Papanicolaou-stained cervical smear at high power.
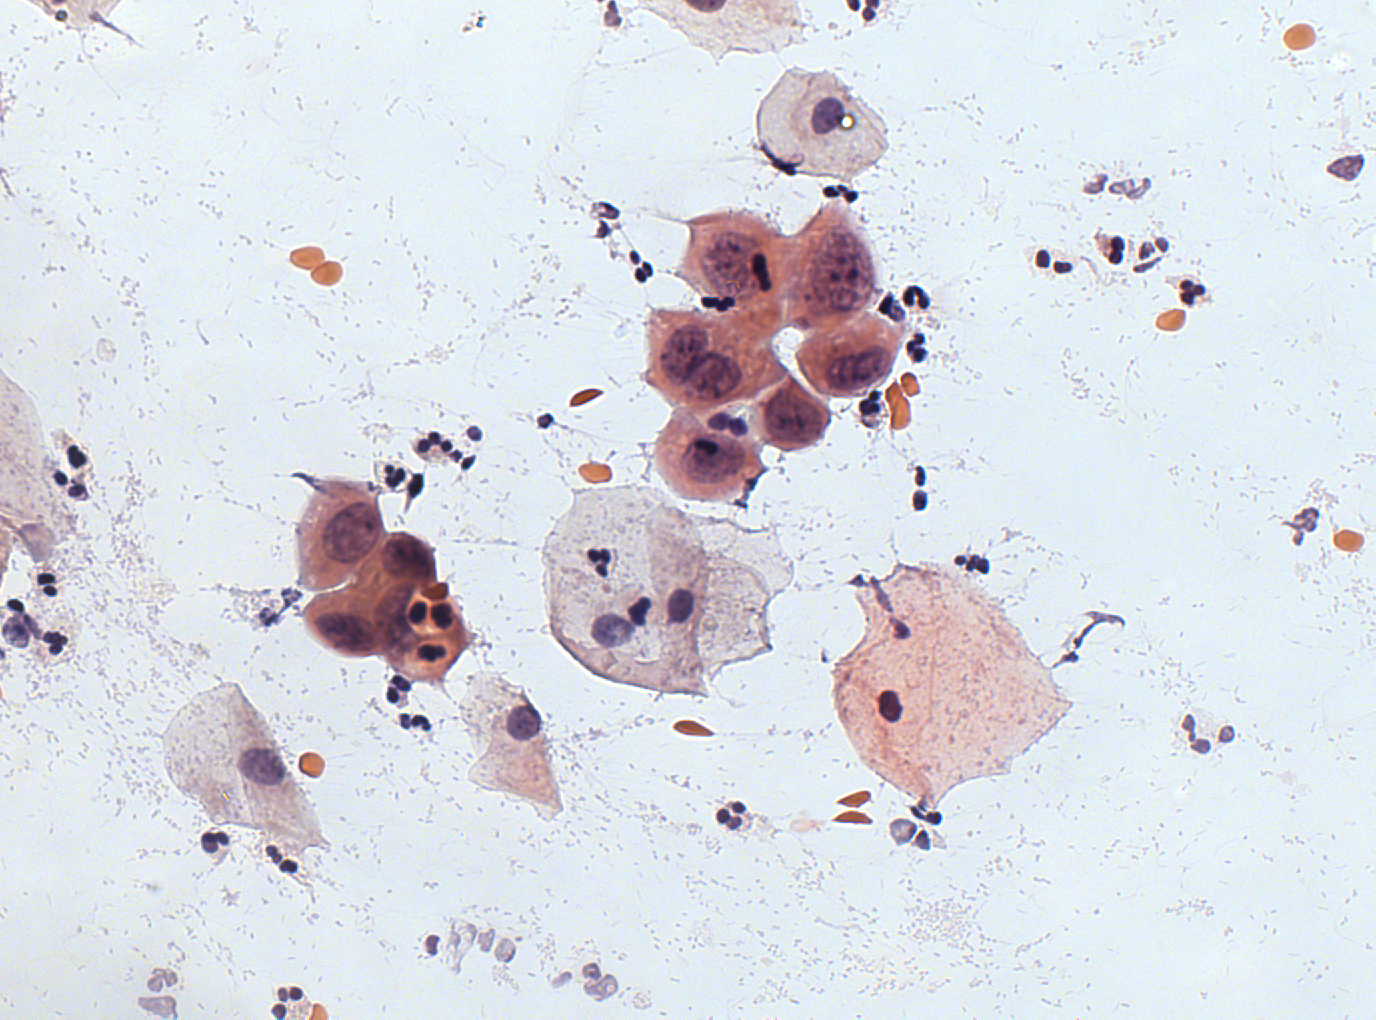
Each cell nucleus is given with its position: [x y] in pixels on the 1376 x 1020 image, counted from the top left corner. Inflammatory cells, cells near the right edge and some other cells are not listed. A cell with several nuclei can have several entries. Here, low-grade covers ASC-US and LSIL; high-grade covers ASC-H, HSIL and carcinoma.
1. NILM: [822 109]
2. High-grade: [730 267]
3. High-grade: [838 274]
4. High-grade: [687 348]
5. High-grade: [870 364]
6. High-grade: [847 373]
7. High-grade: [707 377]
8. High-grade: [790 410]
9. High-grade: [713 455]
10. High-grade: [348 528]
11. High-grade: [409 557]
12. NILM: [675 606]
13. High-grade: [397 610]
14. NILM: [608 622]
15. High-grade: [347 635]
16. NILM: [887 701]
17. NILM: [518 727]
18. NILM: [278 762]
Highest grade among these cells: high-grade range, ASC-H to squamous cell carcinoma.